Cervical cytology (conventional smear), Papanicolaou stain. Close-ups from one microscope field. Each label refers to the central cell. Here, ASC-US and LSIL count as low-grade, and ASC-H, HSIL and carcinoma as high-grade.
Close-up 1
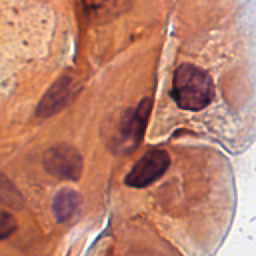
Grade: low-grade range, ASC-US to LSIL
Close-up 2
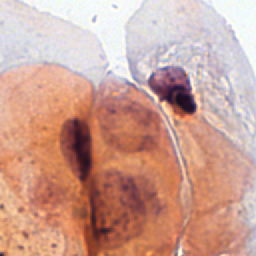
Grade: low-grade range, ASC-US to LSIL
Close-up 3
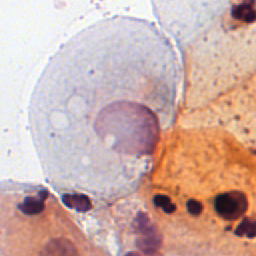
Grade: low-grade range, ASC-US to LSIL
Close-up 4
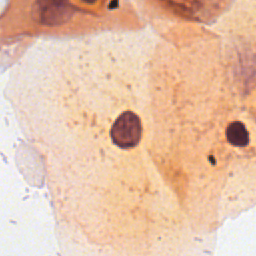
Grade: NILM
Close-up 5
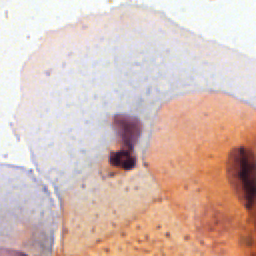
Grade: NILM